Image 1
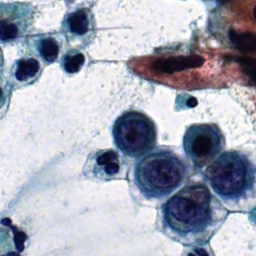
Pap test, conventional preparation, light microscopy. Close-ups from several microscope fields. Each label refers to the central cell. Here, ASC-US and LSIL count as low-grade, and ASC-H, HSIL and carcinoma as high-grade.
Interpretation: high-grade.
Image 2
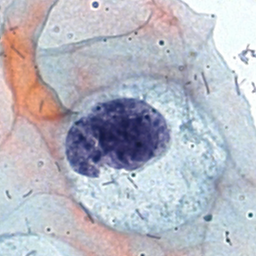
Seen here: atypical or low-grade squamous change (ASC-US or LSIL).
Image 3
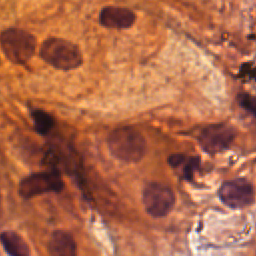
Classified as negative (NILM).
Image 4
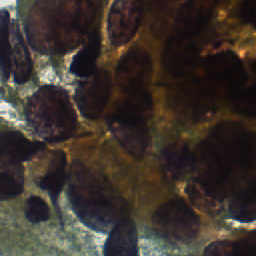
Read as high-grade.
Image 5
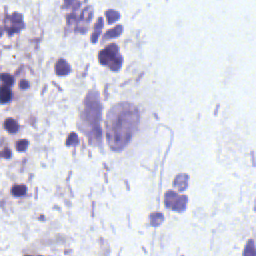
Seen here: negative (NILM).